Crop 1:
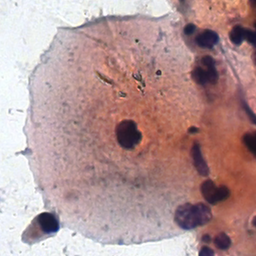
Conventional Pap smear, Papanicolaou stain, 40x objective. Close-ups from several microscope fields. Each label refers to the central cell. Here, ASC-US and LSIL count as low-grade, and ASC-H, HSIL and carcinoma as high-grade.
Negative for intraepithelial lesion or malignancy (NILM).
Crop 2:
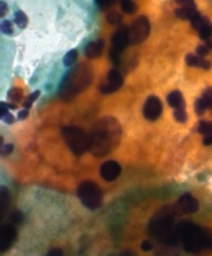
Negative for intraepithelial lesion or malignancy (NILM).
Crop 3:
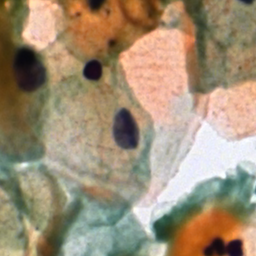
Read as negative for intraepithelial lesion or malignancy (NILM).
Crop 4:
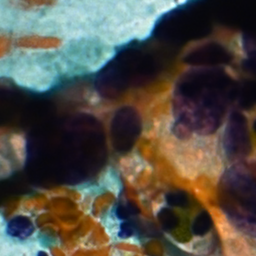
High-grade (ASC-H or worse).
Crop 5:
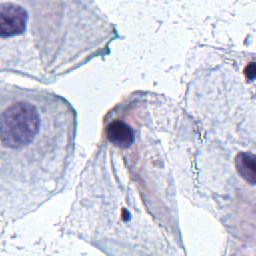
Seen here: negative for intraepithelial lesion or malignancy (NILM).
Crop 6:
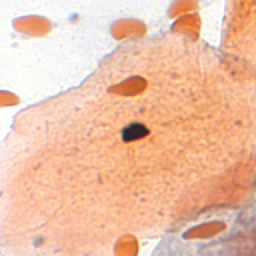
Seen here: negative for intraepithelial lesion or malignancy (NILM).